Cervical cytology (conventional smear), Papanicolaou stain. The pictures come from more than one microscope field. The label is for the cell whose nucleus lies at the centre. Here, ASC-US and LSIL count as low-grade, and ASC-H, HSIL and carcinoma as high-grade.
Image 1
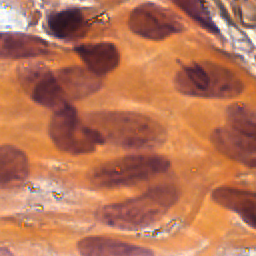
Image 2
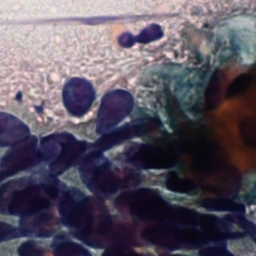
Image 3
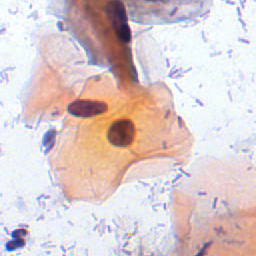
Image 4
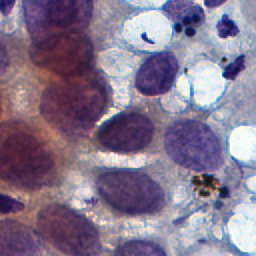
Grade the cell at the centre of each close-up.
Image 1: low-grade
Image 2: high-grade range, ASC-H to squamous cell carcinoma
Image 3: negative for intraepithelial lesion or malignancy (NILM)
Image 4: high-grade range, ASC-H to squamous cell carcinoma